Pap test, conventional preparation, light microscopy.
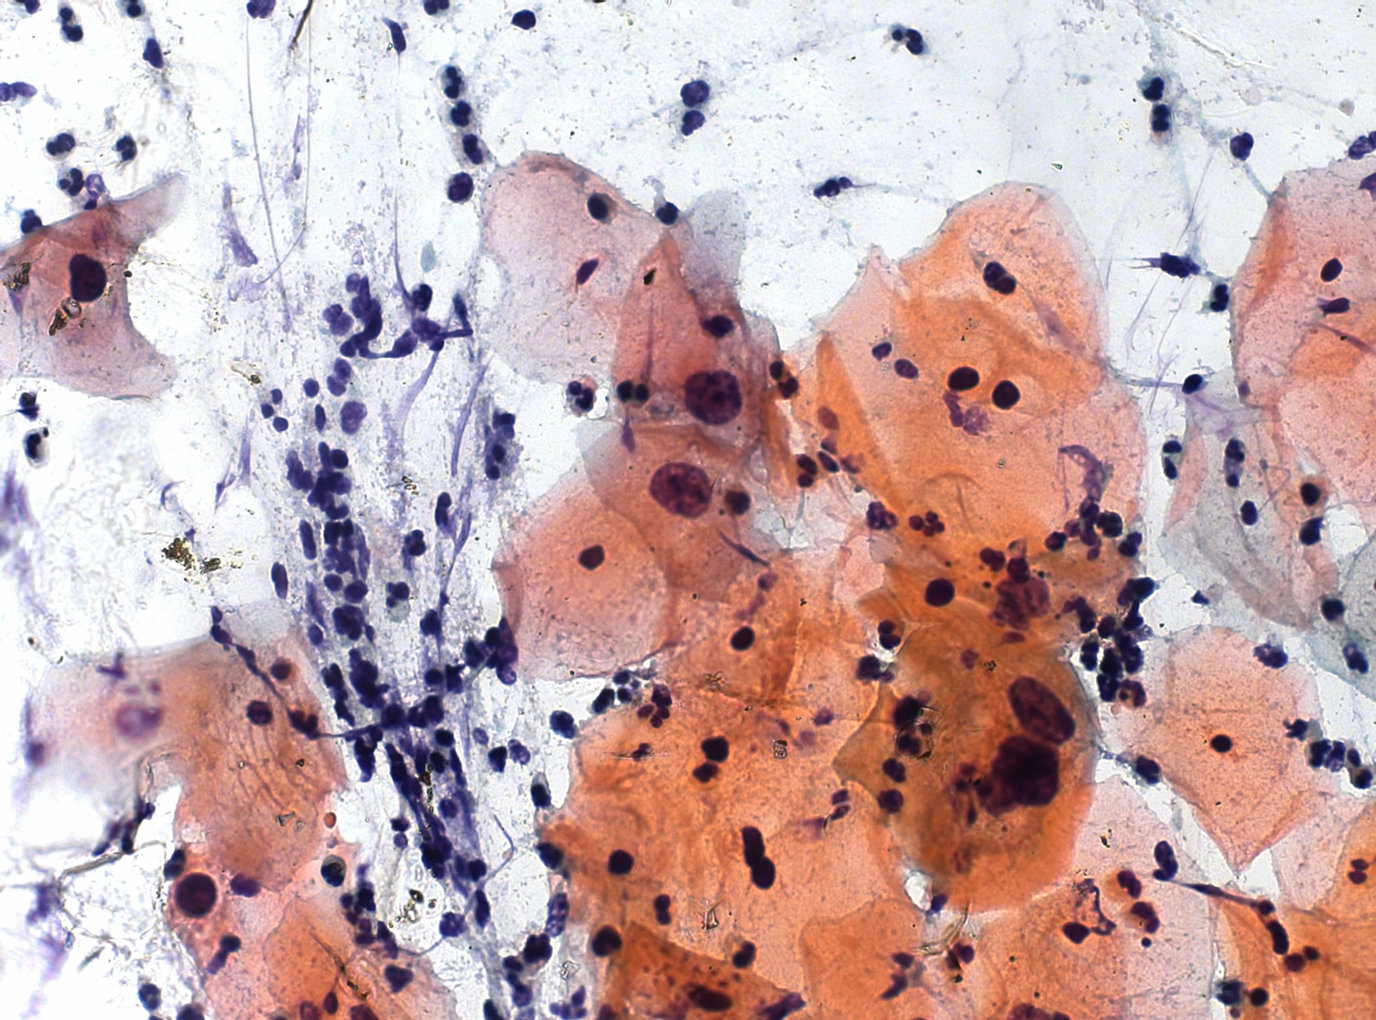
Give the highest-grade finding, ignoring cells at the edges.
Atypical or low-grade squamous change (ASC-US or LSIL).
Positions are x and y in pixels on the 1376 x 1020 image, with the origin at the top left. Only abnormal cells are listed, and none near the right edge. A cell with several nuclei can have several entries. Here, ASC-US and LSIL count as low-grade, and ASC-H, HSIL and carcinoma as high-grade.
1. Low-grade: x=88, y=280
2. Low-grade: x=713, y=390
3. Low-grade: x=682, y=482
4. Low-grade: x=1019, y=603
5. Low-grade: x=1043, y=710
6. Low-grade: x=1027, y=773
7. Low-grade: x=195, y=892